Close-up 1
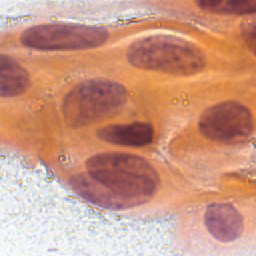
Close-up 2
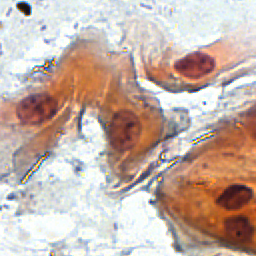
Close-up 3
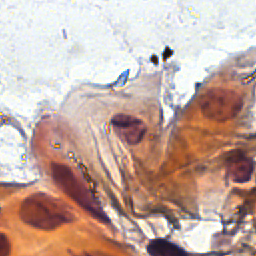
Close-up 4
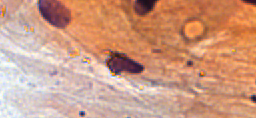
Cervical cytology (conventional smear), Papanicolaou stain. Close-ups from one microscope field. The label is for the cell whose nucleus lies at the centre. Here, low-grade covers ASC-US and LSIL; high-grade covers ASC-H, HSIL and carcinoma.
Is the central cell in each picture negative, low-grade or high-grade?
Close-up 1: low-grade
Close-up 2: NILM
Close-up 3: NILM
Close-up 4: NILM